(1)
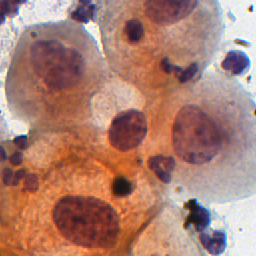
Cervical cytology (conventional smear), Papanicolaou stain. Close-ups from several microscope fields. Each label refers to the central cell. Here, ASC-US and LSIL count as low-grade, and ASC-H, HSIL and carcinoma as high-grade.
Seen here: low-grade (ASC-US or LSIL).
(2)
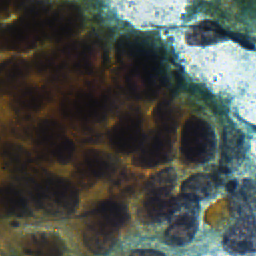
Read as high-grade range, ASC-H to squamous cell carcinoma.
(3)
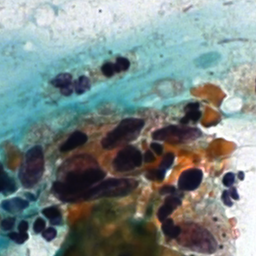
Seen here: high-grade range, ASC-H to squamous cell carcinoma.
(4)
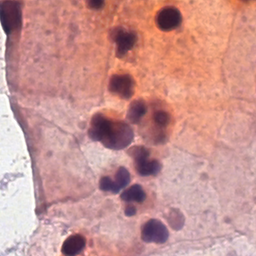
Read as NILM.
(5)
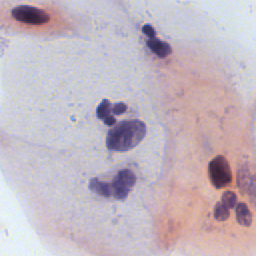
Classified as NILM.
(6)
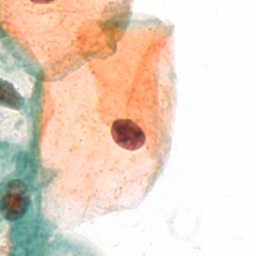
NILM.
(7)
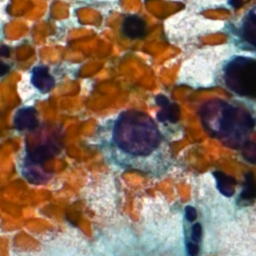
Read as high-grade range, ASC-H to squamous cell carcinoma.
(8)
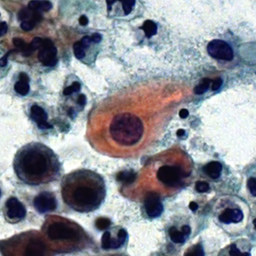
Interpretation: low-grade (ASC-US or LSIL).